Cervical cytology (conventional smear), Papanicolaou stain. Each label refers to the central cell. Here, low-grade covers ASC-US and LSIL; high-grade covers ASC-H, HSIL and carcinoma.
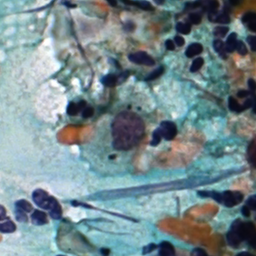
Classified as negative (NILM).